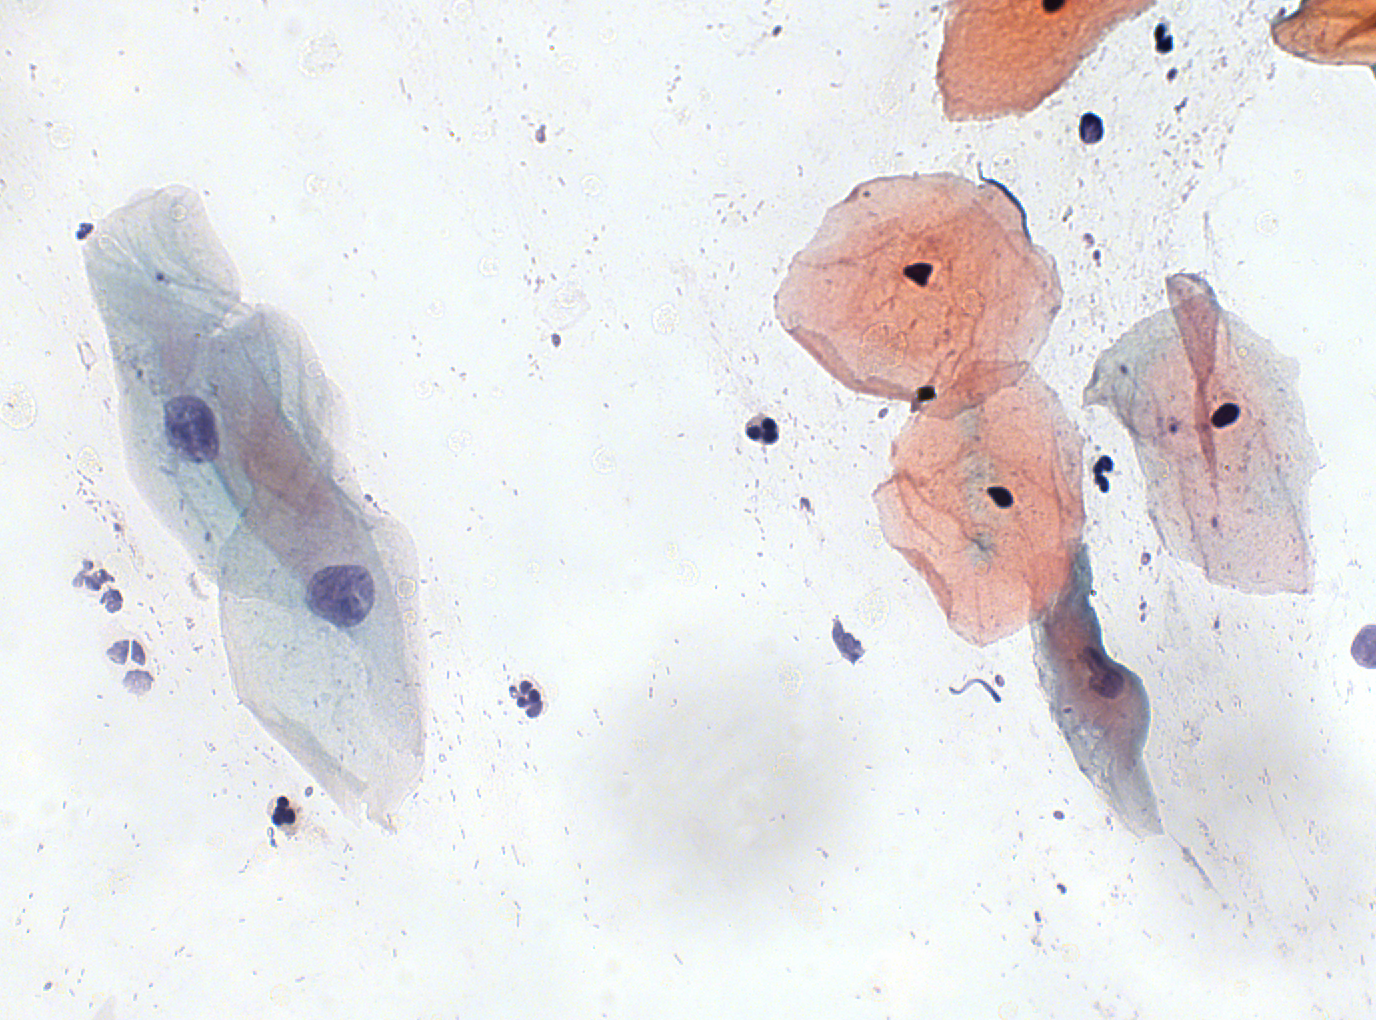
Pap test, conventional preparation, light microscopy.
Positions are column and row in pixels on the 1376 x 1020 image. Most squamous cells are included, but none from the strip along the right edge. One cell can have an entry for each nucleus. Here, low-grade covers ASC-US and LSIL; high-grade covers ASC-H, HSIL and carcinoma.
- column 919, row 272: NILM
- column 1232, row 410: NILM
- column 189, row 424: low-grade
- column 999, row 492: NILM
- column 329, row 596: low-grade
- column 1107, row 667: NILM
Most severe finding listed: low-grade range, ASC-US to LSIL.